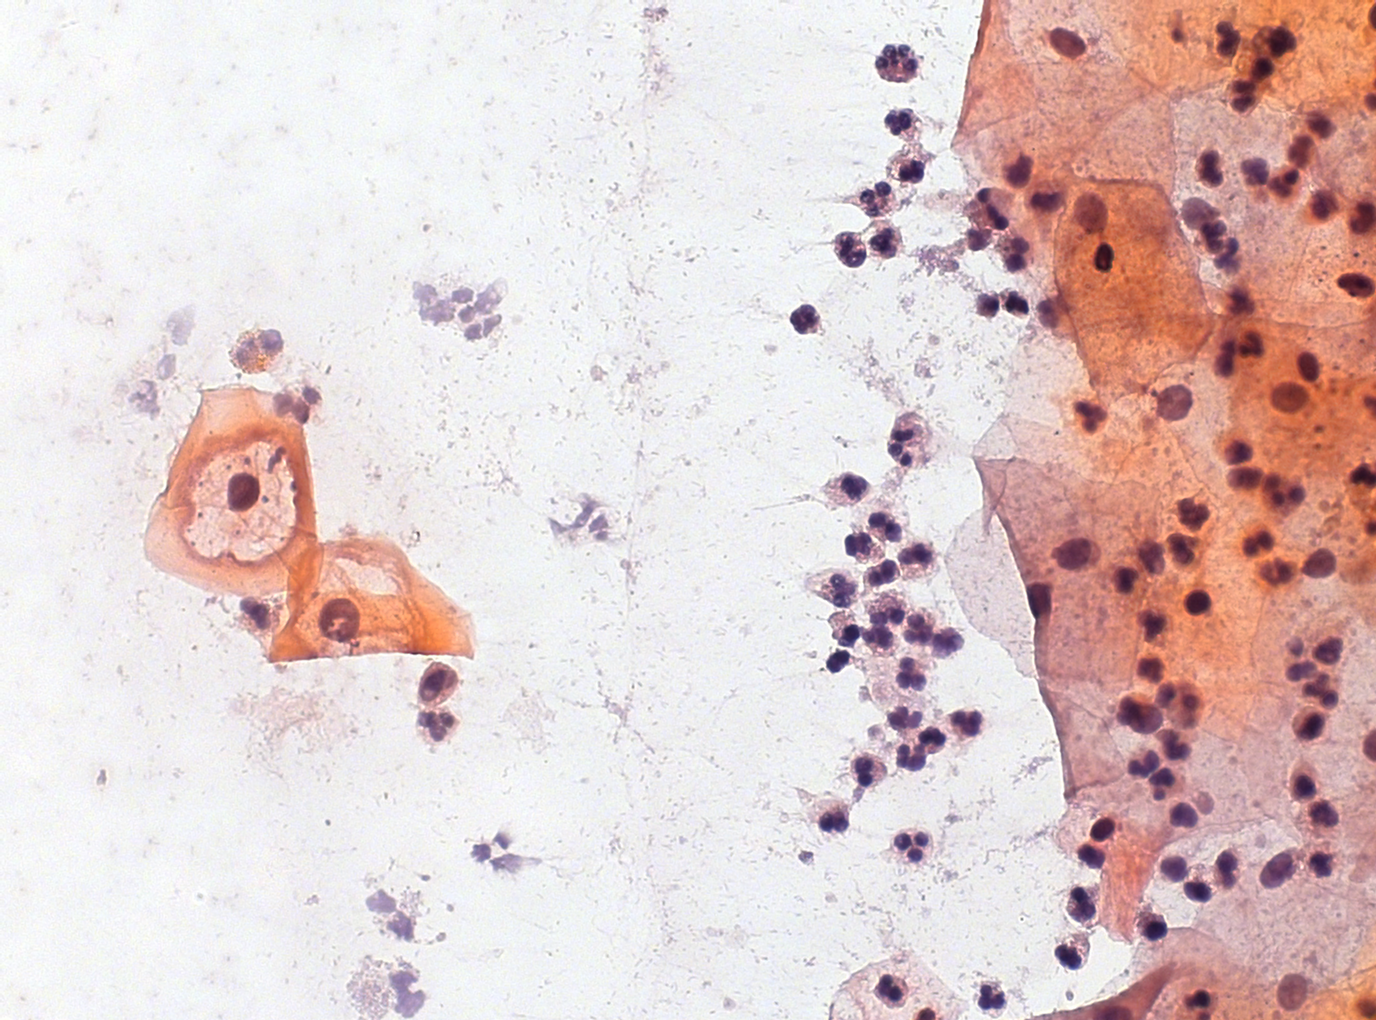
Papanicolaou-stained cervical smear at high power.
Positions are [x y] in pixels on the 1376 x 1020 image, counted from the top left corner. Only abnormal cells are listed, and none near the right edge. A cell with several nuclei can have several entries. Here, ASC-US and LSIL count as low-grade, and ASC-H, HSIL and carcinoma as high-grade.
Atypical or low-grade squamous change (ASC-US or LSIL): [240 488]; [340 622]
Most severe finding listed: low-grade (ASC-US or LSIL).